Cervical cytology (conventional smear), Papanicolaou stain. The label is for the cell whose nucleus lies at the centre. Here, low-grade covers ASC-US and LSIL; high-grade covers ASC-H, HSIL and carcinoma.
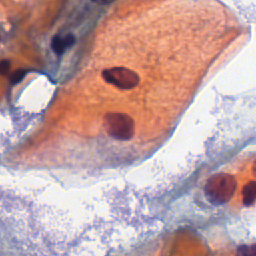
Seen here: NILM.